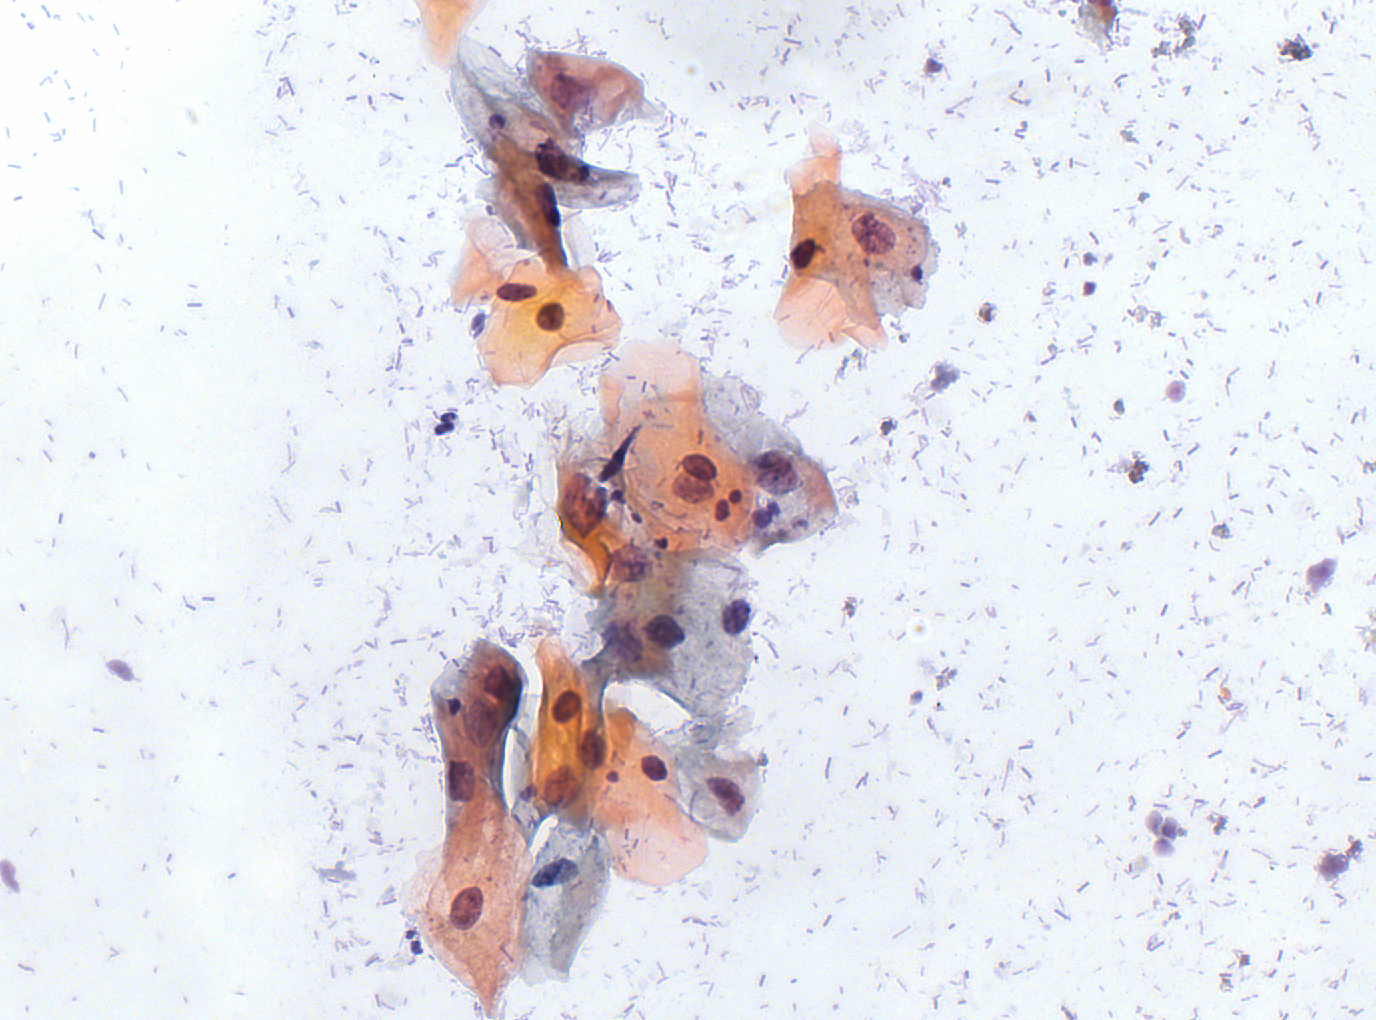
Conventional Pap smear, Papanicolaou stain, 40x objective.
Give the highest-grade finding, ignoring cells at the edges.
Low-grade (ASC-US or LSIL).
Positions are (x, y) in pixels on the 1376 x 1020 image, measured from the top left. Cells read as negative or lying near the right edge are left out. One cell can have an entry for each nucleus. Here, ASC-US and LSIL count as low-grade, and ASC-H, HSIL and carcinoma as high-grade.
Low-grade at (577, 93)
Low-grade at (559, 150)
Low-grade at (550, 202)
Low-grade at (882, 237)
Low-grade at (782, 476)
Low-grade at (587, 504)
Low-grade at (502, 686)
Low-grade at (482, 722)
Low-grade at (465, 766)
Low-grade at (732, 791)